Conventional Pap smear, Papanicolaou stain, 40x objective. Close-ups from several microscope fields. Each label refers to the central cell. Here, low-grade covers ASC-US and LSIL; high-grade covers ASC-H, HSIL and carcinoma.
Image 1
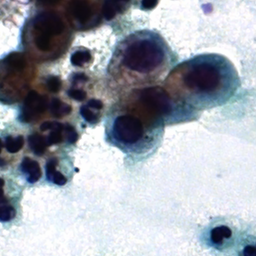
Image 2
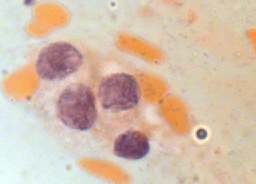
{"image_1": "high-grade", "image_2": "NILM"}